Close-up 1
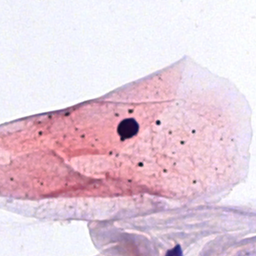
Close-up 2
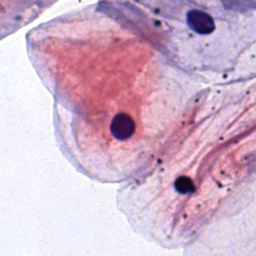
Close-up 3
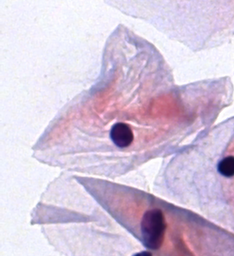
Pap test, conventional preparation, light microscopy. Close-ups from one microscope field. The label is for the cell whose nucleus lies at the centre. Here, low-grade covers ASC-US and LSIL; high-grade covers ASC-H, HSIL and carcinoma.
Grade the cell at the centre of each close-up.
Close-up 1: negative for intraepithelial lesion or malignancy (NILM)
Close-up 2: negative for intraepithelial lesion or malignancy (NILM)
Close-up 3: negative for intraepithelial lesion or malignancy (NILM)